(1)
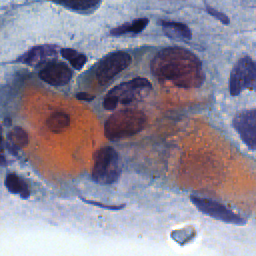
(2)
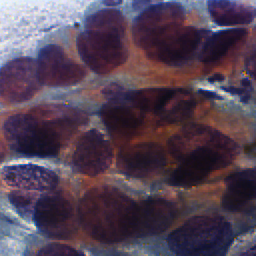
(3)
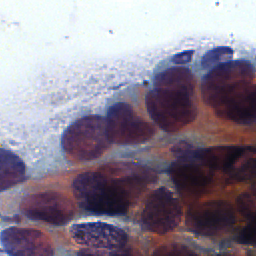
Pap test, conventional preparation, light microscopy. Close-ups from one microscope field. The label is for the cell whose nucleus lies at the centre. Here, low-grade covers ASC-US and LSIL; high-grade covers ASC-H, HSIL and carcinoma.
{"image_1": "high-grade", "image_2": "high-grade", "image_3": "high-grade"}